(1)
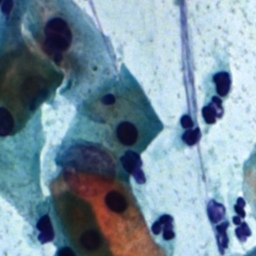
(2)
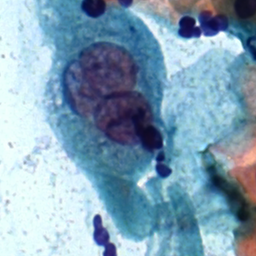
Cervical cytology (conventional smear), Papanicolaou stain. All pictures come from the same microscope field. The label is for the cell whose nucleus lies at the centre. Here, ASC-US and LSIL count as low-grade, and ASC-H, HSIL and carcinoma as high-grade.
Image 1: negative for intraepithelial lesion or malignancy (NILM)
Image 2: atypical or low-grade squamous change (ASC-US or LSIL)